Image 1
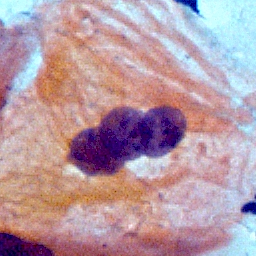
Conventional Pap smear, Papanicolaou stain, 40x objective.
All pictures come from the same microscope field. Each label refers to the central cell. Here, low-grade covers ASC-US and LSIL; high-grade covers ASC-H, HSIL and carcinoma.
Read as low-grade range, ASC-US to LSIL.
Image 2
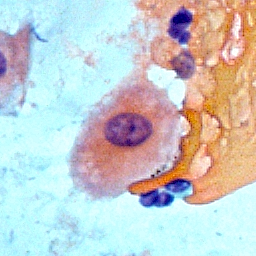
Interpretation: negative for intraepithelial lesion or malignancy (NILM).
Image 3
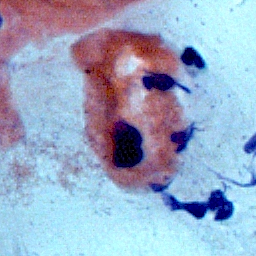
Low-grade range, ASC-US to LSIL.
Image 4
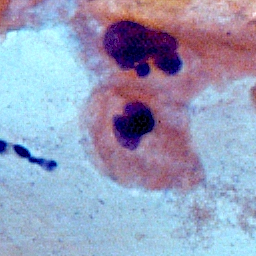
Low-grade range, ASC-US to LSIL.
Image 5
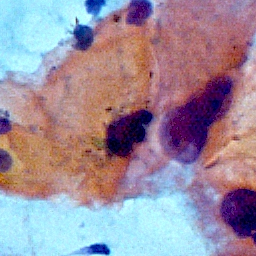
Low-grade range, ASC-US to LSIL.